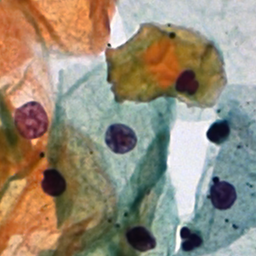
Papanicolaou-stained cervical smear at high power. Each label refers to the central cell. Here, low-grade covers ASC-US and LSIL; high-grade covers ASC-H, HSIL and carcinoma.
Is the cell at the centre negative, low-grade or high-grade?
Seen here: negative (NILM).